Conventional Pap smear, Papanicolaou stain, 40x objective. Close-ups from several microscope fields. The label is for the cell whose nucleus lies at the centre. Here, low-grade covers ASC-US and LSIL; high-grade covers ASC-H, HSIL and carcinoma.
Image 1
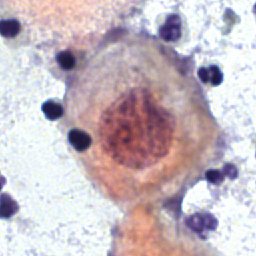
Interpretation: low-grade.
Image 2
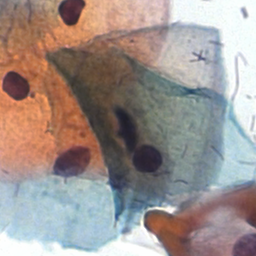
Read as NILM.
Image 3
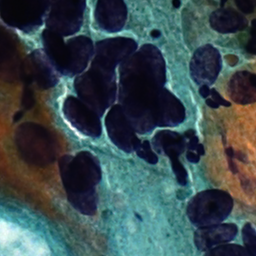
High-grade squamous abnormality (ASC-H, HSIL or carcinoma).
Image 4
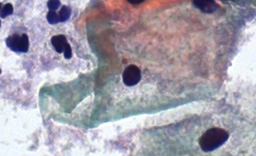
Interpretation: NILM.